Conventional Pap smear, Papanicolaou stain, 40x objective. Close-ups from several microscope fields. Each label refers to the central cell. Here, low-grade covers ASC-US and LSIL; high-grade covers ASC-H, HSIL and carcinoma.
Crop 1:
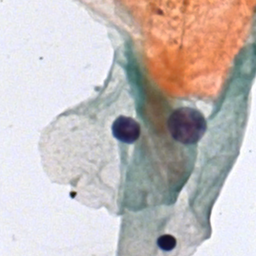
Seen here: negative (NILM).
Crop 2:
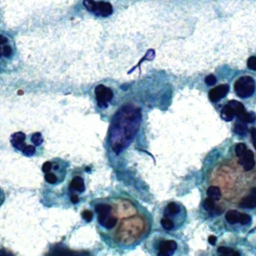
Interpretation: high-grade squamous abnormality (ASC-H, HSIL or carcinoma).
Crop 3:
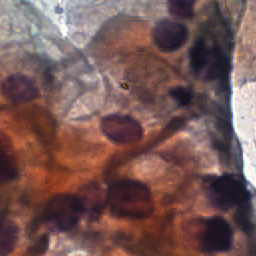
Atypical or low-grade squamous change (ASC-US or LSIL).
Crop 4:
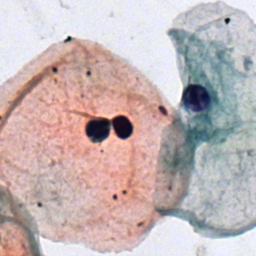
Read as negative (NILM).